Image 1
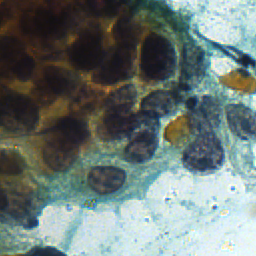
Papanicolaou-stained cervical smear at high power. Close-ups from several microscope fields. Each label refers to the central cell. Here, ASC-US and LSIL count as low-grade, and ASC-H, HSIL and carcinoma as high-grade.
Grade: high-grade
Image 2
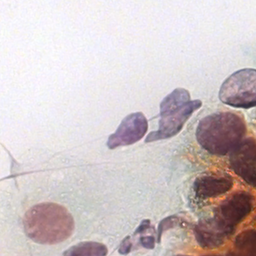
Grade: high-grade
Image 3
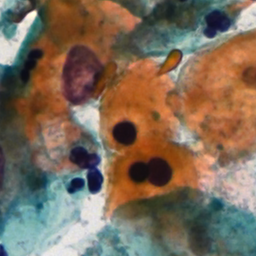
Grade: atypical or low-grade squamous change (ASC-US or LSIL)
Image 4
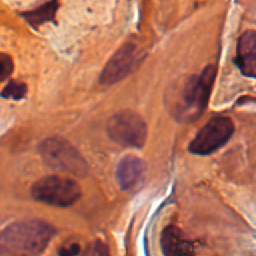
Grade: atypical or low-grade squamous change (ASC-US or LSIL)
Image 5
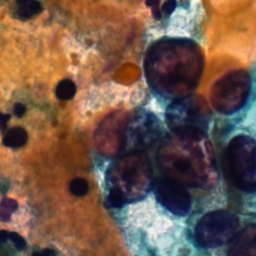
Grade: high-grade
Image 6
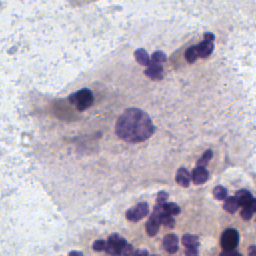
Grade: negative for intraepithelial lesion or malignancy (NILM)
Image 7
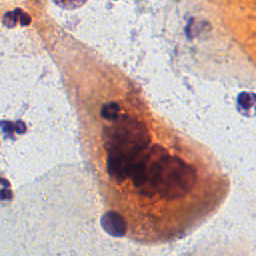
Grade: atypical or low-grade squamous change (ASC-US or LSIL)
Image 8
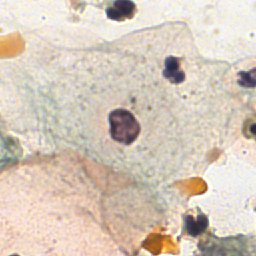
Grade: negative for intraepithelial lesion or malignancy (NILM)